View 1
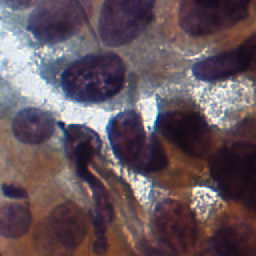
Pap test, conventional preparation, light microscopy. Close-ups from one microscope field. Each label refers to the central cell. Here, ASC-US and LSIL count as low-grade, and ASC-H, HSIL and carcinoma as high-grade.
Grade: high-grade
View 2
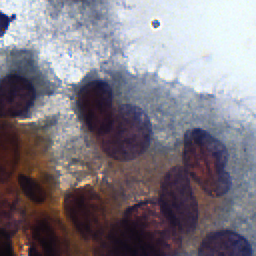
Grade: high-grade